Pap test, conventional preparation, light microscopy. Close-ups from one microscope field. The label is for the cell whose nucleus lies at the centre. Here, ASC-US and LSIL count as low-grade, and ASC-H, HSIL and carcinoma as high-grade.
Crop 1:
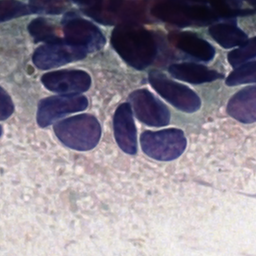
Classified as high-grade (ASC-H or worse).
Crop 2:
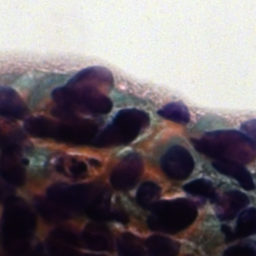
Classified as high-grade (ASC-H or worse).
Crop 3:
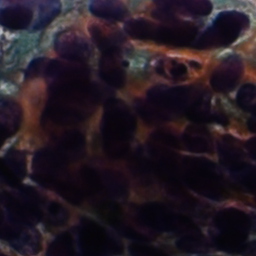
Read as high-grade (ASC-H or worse).
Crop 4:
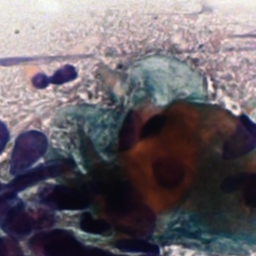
Seen here: high-grade (ASC-H or worse).
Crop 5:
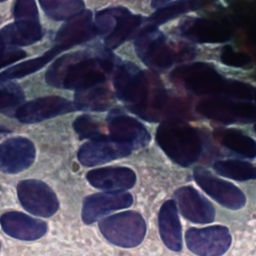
Classified as high-grade (ASC-H or worse).